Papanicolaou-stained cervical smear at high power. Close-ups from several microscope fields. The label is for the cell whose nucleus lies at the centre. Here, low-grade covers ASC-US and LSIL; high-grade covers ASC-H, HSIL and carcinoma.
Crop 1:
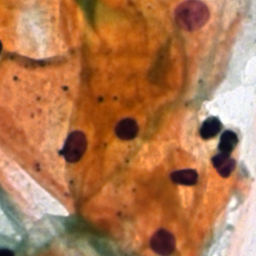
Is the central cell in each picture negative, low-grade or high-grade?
Read as NILM.
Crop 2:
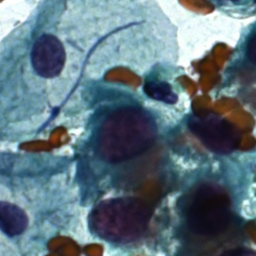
Read as high-grade range, ASC-H to squamous cell carcinoma.
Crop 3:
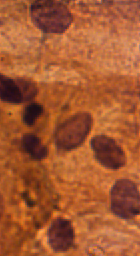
NILM.
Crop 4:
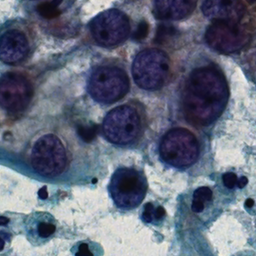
Interpretation: high-grade range, ASC-H to squamous cell carcinoma.
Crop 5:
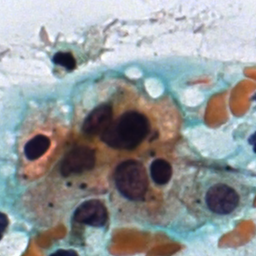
Read as high-grade range, ASC-H to squamous cell carcinoma.
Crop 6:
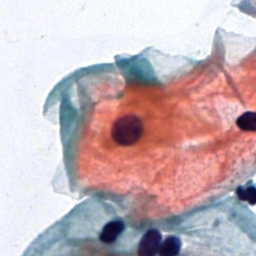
Classified as NILM.